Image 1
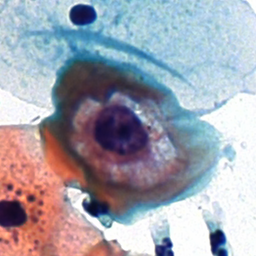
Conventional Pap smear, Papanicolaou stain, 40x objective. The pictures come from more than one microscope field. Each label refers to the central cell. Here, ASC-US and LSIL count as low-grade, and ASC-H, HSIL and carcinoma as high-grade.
Seen here: low-grade (ASC-US or LSIL).
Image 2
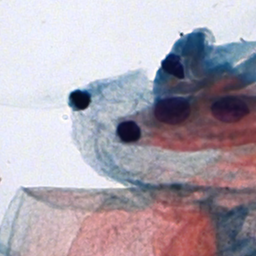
Classified as negative (NILM).
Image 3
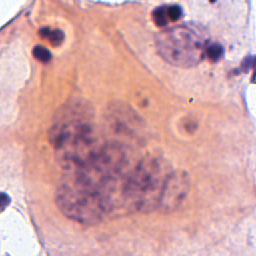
Low-grade (ASC-US or LSIL).
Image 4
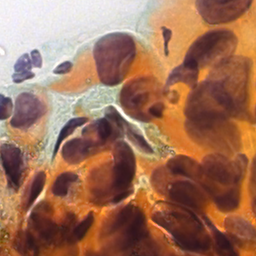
High-grade.
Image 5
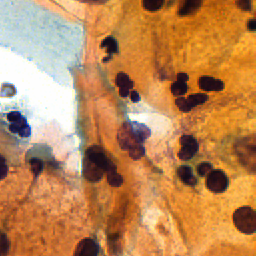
Classified as negative (NILM).
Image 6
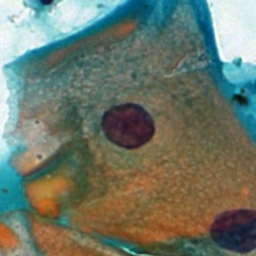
Classified as low-grade (ASC-US or LSIL).